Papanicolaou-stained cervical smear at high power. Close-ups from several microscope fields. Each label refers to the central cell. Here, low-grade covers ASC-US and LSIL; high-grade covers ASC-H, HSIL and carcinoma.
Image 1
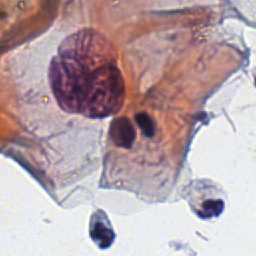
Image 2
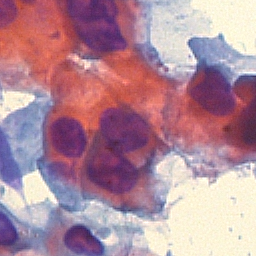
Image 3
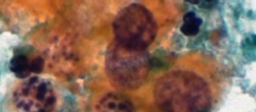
Image 1: negative (NILM)
Image 2: low-grade (ASC-US or LSIL)
Image 3: high-grade squamous abnormality (ASC-H, HSIL or carcinoma)